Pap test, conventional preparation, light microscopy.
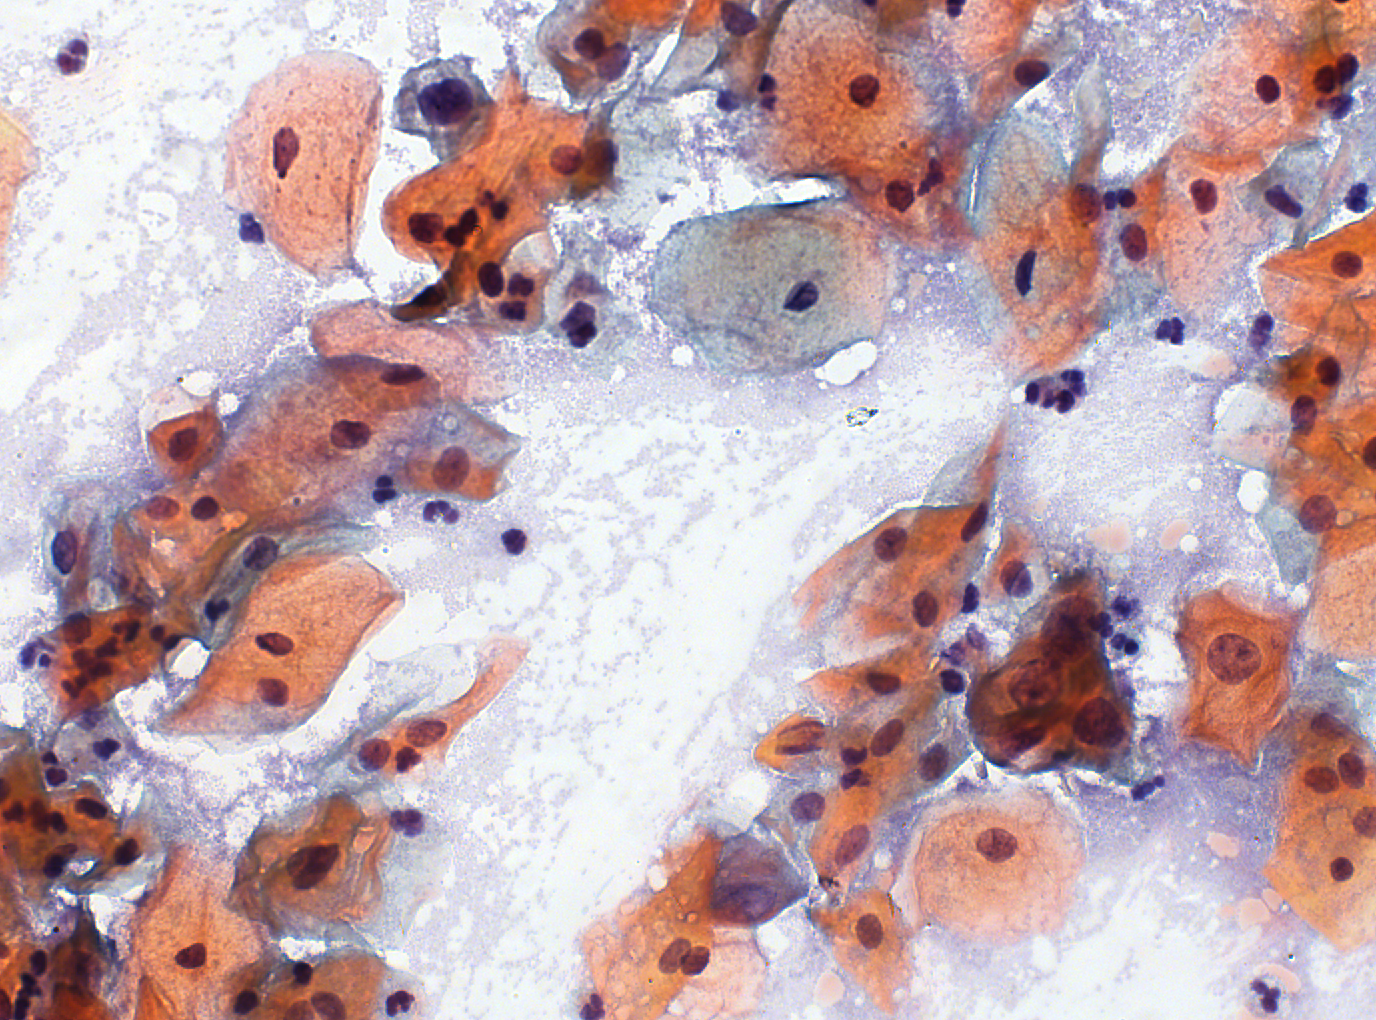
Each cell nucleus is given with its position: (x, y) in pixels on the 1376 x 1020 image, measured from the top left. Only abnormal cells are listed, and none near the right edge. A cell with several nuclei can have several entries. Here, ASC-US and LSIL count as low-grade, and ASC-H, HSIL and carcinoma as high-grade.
Low-grade at (447, 99)
Low-grade at (1072, 631)
Low-grade at (1234, 661)
Low-grade at (1034, 686)
Low-grade at (1097, 717)
Low-grade at (1029, 721)
Low-grade at (317, 861)
Low-grade at (747, 897)
Most severe finding listed: low-grade range, ASC-US to LSIL.